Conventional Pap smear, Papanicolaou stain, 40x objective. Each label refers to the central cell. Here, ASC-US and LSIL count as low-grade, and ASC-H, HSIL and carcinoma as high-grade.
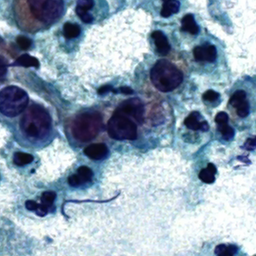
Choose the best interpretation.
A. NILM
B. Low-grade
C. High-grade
C. High-grade